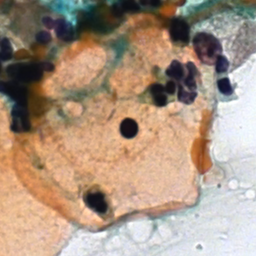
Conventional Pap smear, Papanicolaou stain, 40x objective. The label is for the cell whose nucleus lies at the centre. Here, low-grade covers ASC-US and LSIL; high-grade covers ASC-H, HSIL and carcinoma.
{"grade": "NILM"}